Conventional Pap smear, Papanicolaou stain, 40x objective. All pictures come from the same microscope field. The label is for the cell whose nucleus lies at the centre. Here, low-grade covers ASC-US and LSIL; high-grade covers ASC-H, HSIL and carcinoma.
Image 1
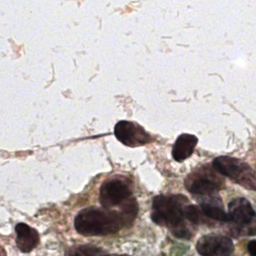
Interpretation: high-grade.
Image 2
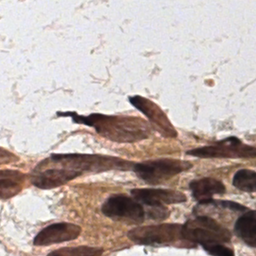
High-grade.
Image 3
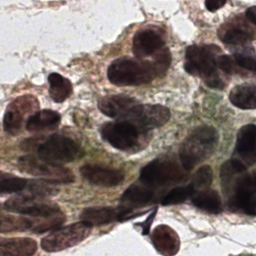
Interpretation: high-grade.